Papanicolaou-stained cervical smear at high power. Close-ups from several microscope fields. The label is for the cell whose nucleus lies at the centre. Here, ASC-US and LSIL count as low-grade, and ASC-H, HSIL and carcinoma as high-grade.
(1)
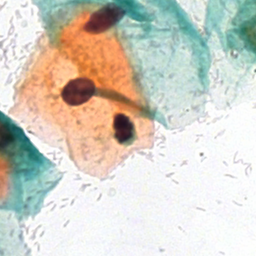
Interpretation: negative for intraepithelial lesion or malignancy (NILM).
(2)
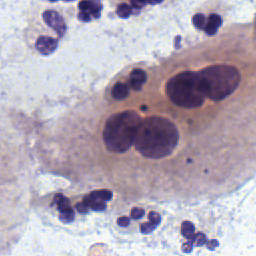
Read as low-grade range, ASC-US to LSIL.
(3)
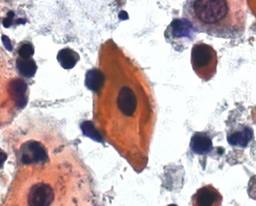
Read as negative for intraepithelial lesion or malignancy (NILM).
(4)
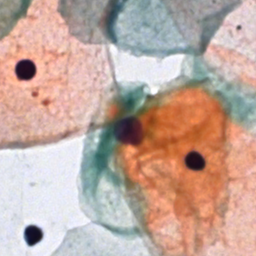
Seen here: negative for intraepithelial lesion or malignancy (NILM).
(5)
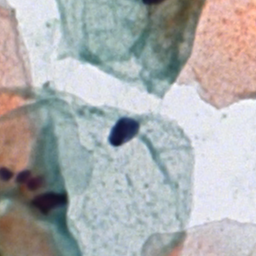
Classified as negative for intraepithelial lesion or malignancy (NILM).
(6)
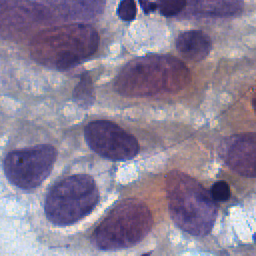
Interpretation: high-grade squamous abnormality (ASC-H, HSIL or carcinoma).
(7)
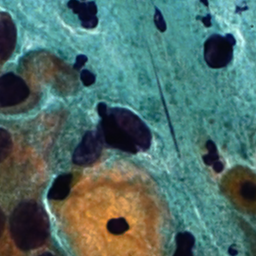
High-grade squamous abnormality (ASC-H, HSIL or carcinoma).
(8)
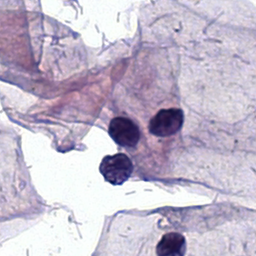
Negative for intraepithelial lesion or malignancy (NILM).